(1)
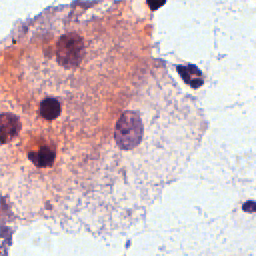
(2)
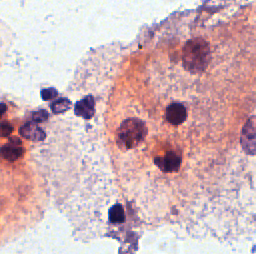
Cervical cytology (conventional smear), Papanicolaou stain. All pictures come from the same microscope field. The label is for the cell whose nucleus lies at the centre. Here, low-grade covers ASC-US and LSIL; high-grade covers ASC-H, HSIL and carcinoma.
Image 1: negative (NILM)
Image 2: negative (NILM)